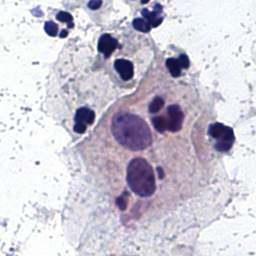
Papanicolaou-stained cervical smear at high power.
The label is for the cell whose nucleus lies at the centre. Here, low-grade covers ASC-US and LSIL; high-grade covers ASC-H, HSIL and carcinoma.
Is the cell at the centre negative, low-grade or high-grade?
Interpretation: NILM.